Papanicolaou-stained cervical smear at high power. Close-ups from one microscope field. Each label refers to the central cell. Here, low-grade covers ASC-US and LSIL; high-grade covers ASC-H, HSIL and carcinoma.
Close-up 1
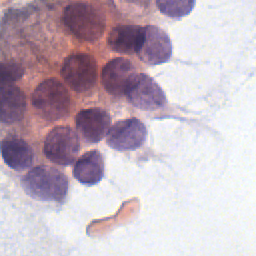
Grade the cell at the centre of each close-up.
Negative for intraepithelial lesion or malignancy (NILM).
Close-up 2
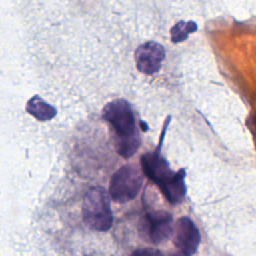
Classified as negative for intraepithelial lesion or malignancy (NILM).
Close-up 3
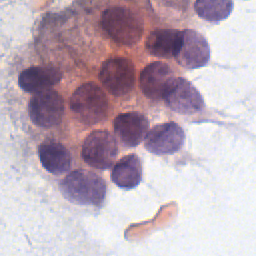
Negative for intraepithelial lesion or malignancy (NILM).
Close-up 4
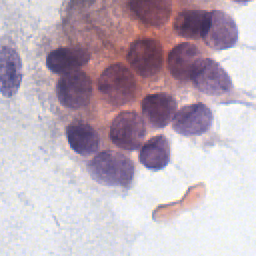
Negative for intraepithelial lesion or malignancy (NILM).
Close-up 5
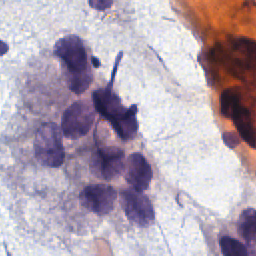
Read as negative for intraepithelial lesion or malignancy (NILM).